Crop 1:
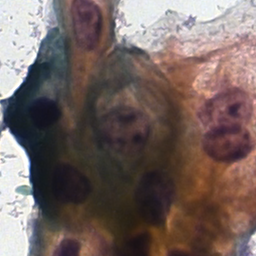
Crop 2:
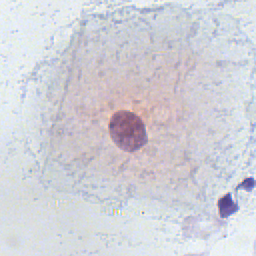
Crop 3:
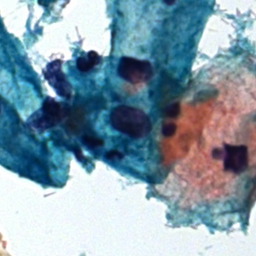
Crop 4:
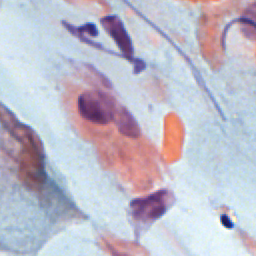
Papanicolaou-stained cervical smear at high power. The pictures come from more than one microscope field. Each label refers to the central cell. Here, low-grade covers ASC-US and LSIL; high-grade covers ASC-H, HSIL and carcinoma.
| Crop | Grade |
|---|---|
| 1 | low-grade (ASC-US or LSIL) |
| 2 | NILM |
| 3 | NILM |
| 4 | NILM |